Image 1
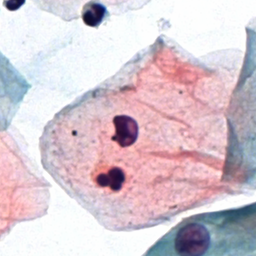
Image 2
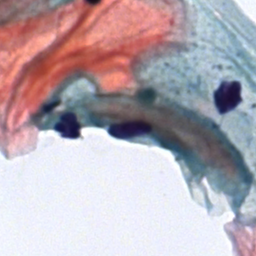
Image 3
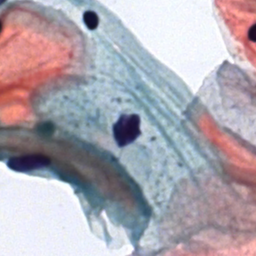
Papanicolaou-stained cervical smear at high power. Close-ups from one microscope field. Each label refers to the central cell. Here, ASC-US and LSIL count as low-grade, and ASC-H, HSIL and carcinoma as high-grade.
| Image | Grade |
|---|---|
| 1 | negative for intraepithelial lesion or malignancy (NILM) |
| 2 | negative for intraepithelial lesion or malignancy (NILM) |
| 3 | negative for intraepithelial lesion or malignancy (NILM) |